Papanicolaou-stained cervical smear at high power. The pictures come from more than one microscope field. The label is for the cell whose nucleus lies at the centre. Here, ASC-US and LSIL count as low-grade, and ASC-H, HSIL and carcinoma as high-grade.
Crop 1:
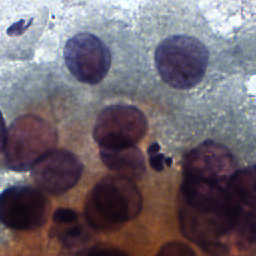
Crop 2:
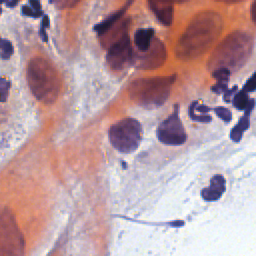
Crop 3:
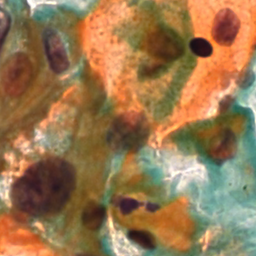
Crop 1: high-grade (ASC-H or worse)
Crop 2: negative for intraepithelial lesion or malignancy (NILM)
Crop 3: negative for intraepithelial lesion or malignancy (NILM)